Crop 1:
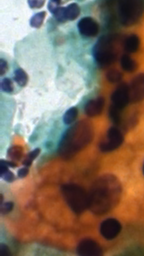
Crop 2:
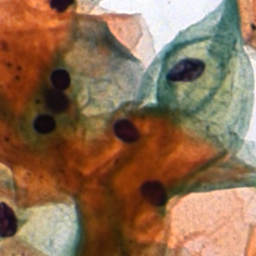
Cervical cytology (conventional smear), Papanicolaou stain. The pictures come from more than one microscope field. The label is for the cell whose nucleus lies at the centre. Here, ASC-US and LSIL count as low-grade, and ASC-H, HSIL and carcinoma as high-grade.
Crop 1: negative (NILM)
Crop 2: negative (NILM)